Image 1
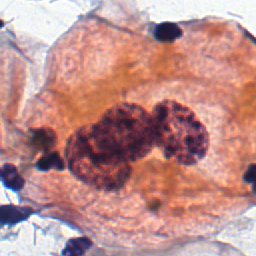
Papanicolaou-stained cervical smear at high power.
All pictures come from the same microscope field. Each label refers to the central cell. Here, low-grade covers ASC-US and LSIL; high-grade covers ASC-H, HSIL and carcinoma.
Interpretation: low-grade.
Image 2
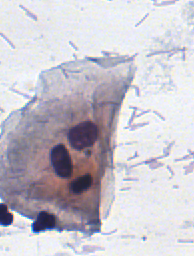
Read as negative for intraepithelial lesion or malignancy (NILM).
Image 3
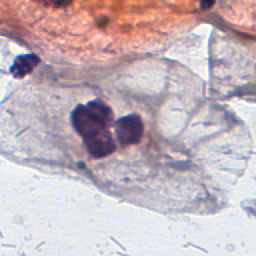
Interpretation: negative for intraepithelial lesion or malignancy (NILM).
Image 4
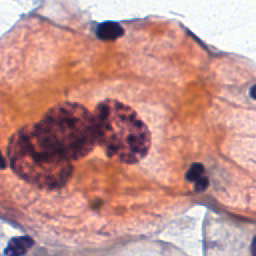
Seen here: low-grade.
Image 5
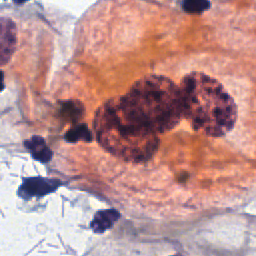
Classified as low-grade.